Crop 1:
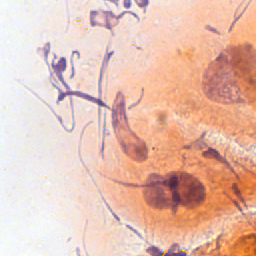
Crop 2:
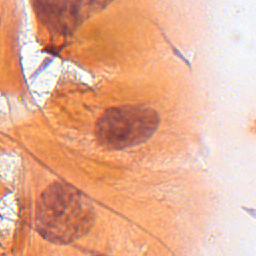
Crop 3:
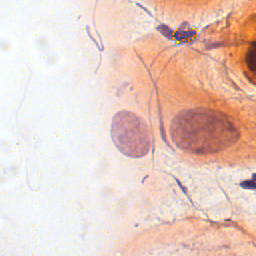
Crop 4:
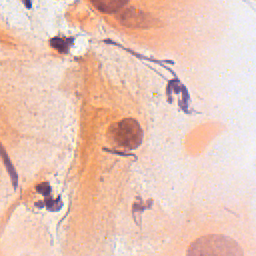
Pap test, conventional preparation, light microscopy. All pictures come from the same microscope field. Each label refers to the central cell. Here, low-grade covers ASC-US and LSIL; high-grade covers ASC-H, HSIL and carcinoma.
{"crop_1": "low-grade", "crop_2": "low-grade", "crop_3": "low-grade", "crop_4": "NILM"}